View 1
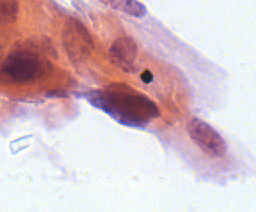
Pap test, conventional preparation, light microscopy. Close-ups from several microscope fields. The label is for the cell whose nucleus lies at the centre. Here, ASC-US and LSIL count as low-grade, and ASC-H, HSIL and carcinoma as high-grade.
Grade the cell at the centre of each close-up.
Read as low-grade range, ASC-US to LSIL.
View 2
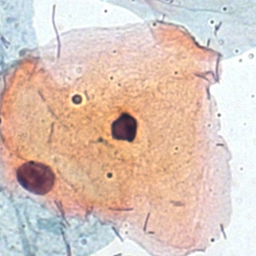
Negative for intraepithelial lesion or malignancy (NILM).
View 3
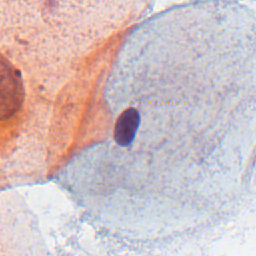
Read as negative for intraepithelial lesion or malignancy (NILM).
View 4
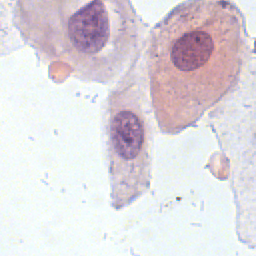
Classified as negative for intraepithelial lesion or malignancy (NILM).
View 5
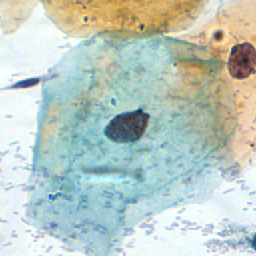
Interpretation: negative for intraepithelial lesion or malignancy (NILM).